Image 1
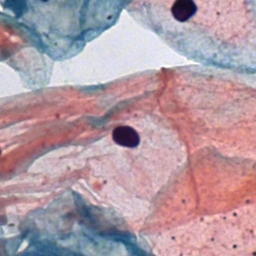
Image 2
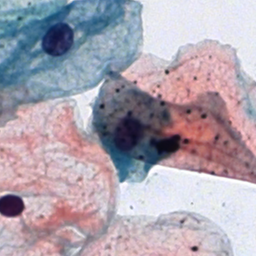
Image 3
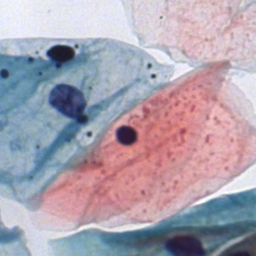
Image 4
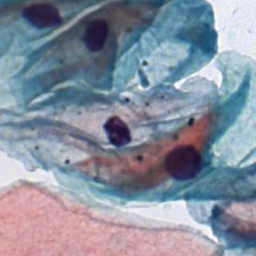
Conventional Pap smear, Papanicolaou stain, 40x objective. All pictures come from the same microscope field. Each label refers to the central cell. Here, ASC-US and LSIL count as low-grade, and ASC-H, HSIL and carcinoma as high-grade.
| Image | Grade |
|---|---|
| 1 | NILM |
| 2 | NILM |
| 3 | NILM |
| 4 | NILM |